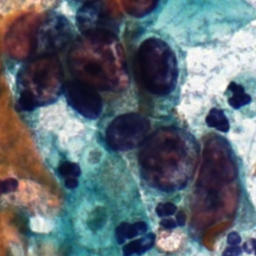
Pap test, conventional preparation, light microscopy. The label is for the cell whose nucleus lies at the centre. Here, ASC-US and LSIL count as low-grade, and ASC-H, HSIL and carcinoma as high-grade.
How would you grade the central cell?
High-grade (ASC-H or worse).